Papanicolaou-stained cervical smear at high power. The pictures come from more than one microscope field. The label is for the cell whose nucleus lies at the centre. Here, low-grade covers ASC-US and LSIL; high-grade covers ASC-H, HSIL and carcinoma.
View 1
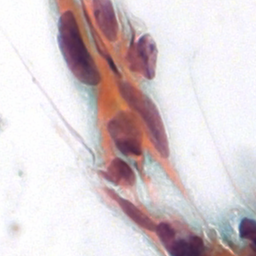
Read as high-grade squamous abnormality (ASC-H, HSIL or carcinoma).
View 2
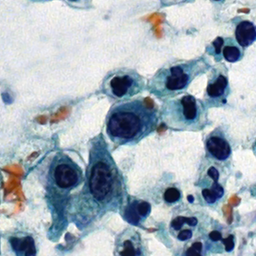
Seen here: high-grade squamous abnormality (ASC-H, HSIL or carcinoma).
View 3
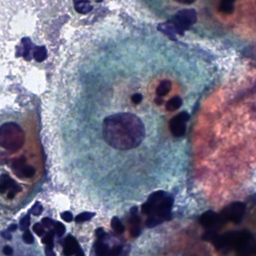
Seen here: NILM.
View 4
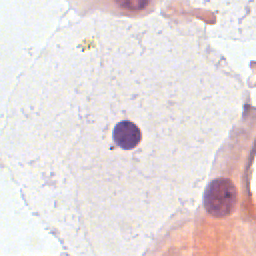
Classified as NILM.
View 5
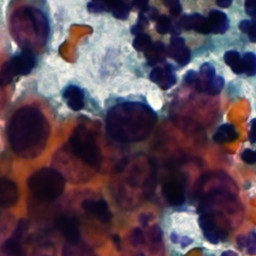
Interpretation: high-grade squamous abnormality (ASC-H, HSIL or carcinoma).
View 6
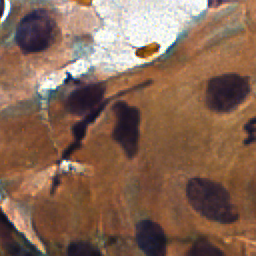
Interpretation: low-grade range, ASC-US to LSIL.
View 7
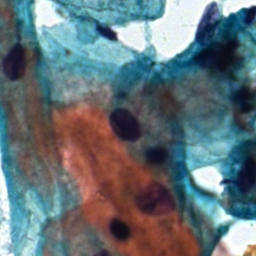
Interpretation: NILM.
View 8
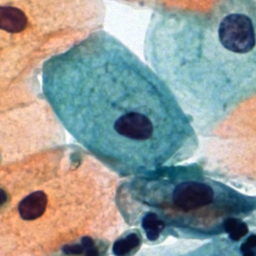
Read as NILM.